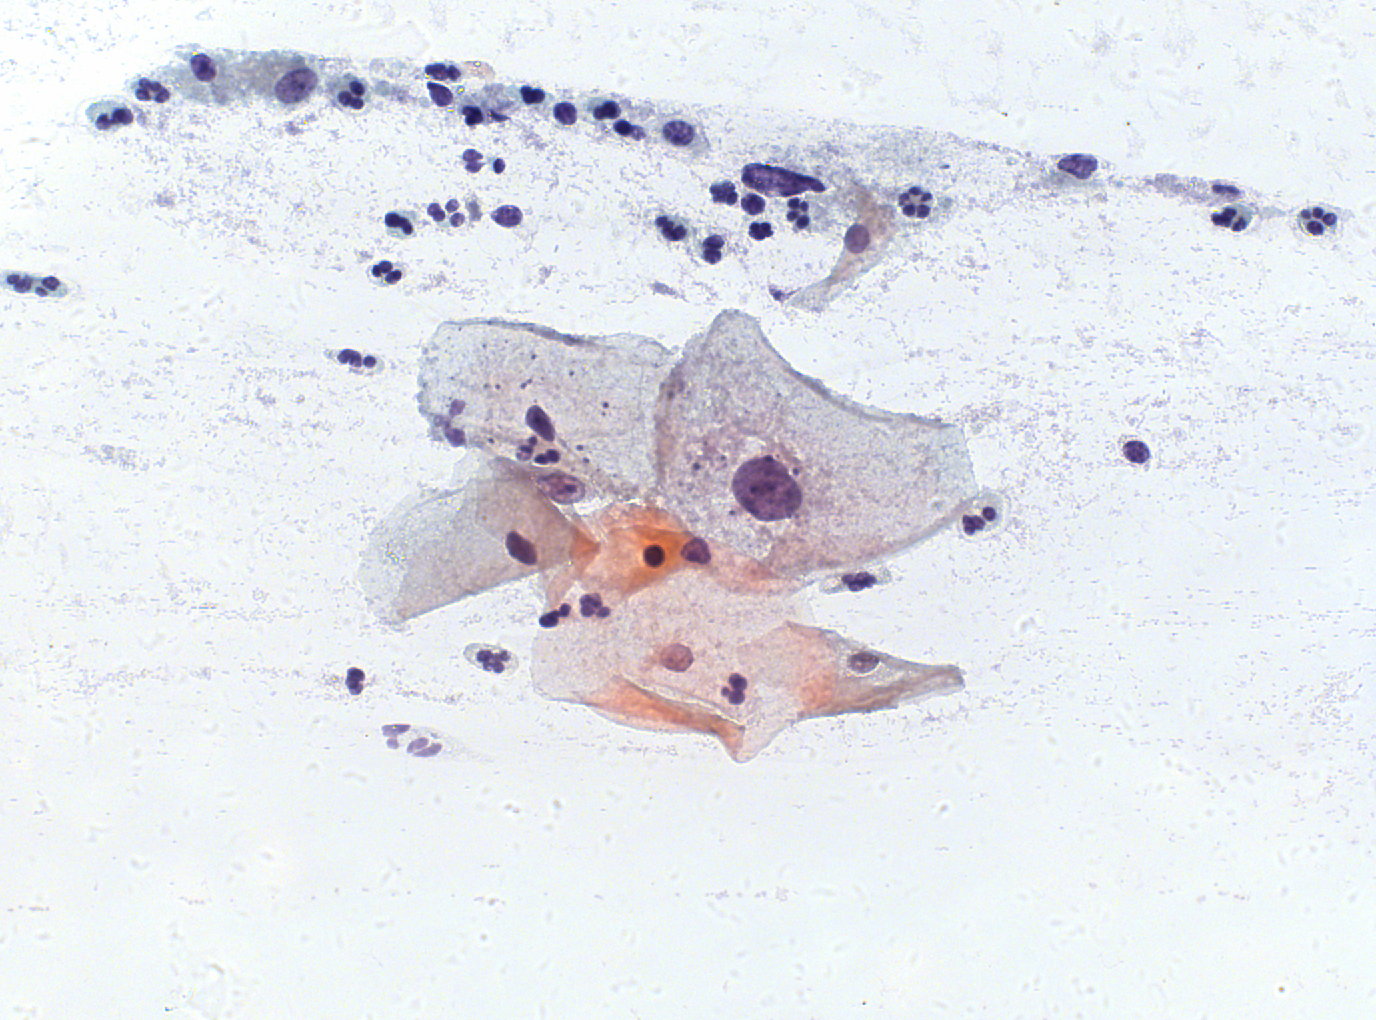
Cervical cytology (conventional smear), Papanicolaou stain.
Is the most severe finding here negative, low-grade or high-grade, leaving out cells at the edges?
Low-grade (ASC-US or LSIL).
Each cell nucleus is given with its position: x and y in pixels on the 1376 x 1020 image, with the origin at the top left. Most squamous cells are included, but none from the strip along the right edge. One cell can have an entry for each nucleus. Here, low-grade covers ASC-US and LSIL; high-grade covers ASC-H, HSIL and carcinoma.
- x=300, y=80: NILM
- x=855, y=237: NILM
- x=535, y=424: NILM
- x=568, y=487: NILM
- x=774, y=493: low-grade
- x=695, y=549: NILM
- x=528, y=550: NILM
- x=648, y=550: NILM
- x=674, y=657: NILM
Listed nuclei by grade: 8 NILM and 1 low-grade.